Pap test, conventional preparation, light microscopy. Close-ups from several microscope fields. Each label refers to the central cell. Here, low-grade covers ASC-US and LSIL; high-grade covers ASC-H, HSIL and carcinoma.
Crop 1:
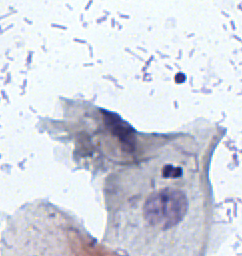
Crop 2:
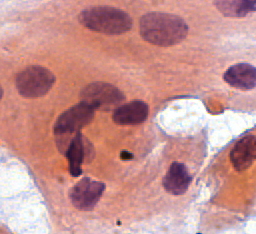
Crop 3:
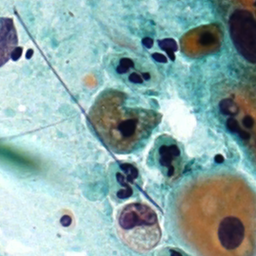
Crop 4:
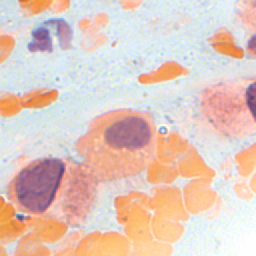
Crop 1: NILM
Crop 2: NILM
Crop 3: NILM
Crop 4: NILM